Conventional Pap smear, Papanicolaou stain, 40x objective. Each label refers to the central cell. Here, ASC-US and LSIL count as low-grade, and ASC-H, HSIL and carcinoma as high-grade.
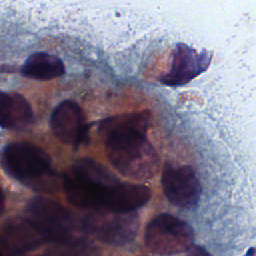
Interpretation: high-grade range, ASC-H to squamous cell carcinoma.